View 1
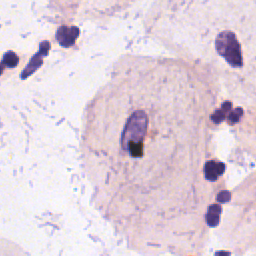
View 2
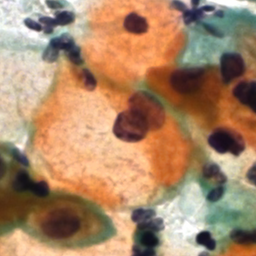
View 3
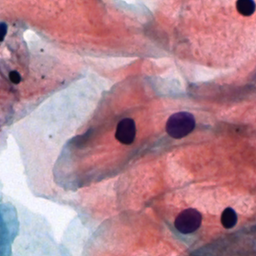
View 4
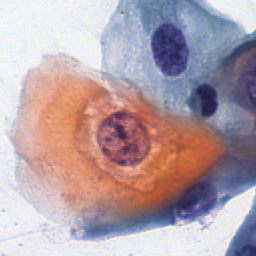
Cervical cytology (conventional smear), Papanicolaou stain.
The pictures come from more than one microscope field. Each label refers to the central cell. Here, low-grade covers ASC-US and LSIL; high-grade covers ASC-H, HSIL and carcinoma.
{"view_1": "NILM", "view_2": "NILM", "view_3": "NILM", "view_4": "low-grade"}